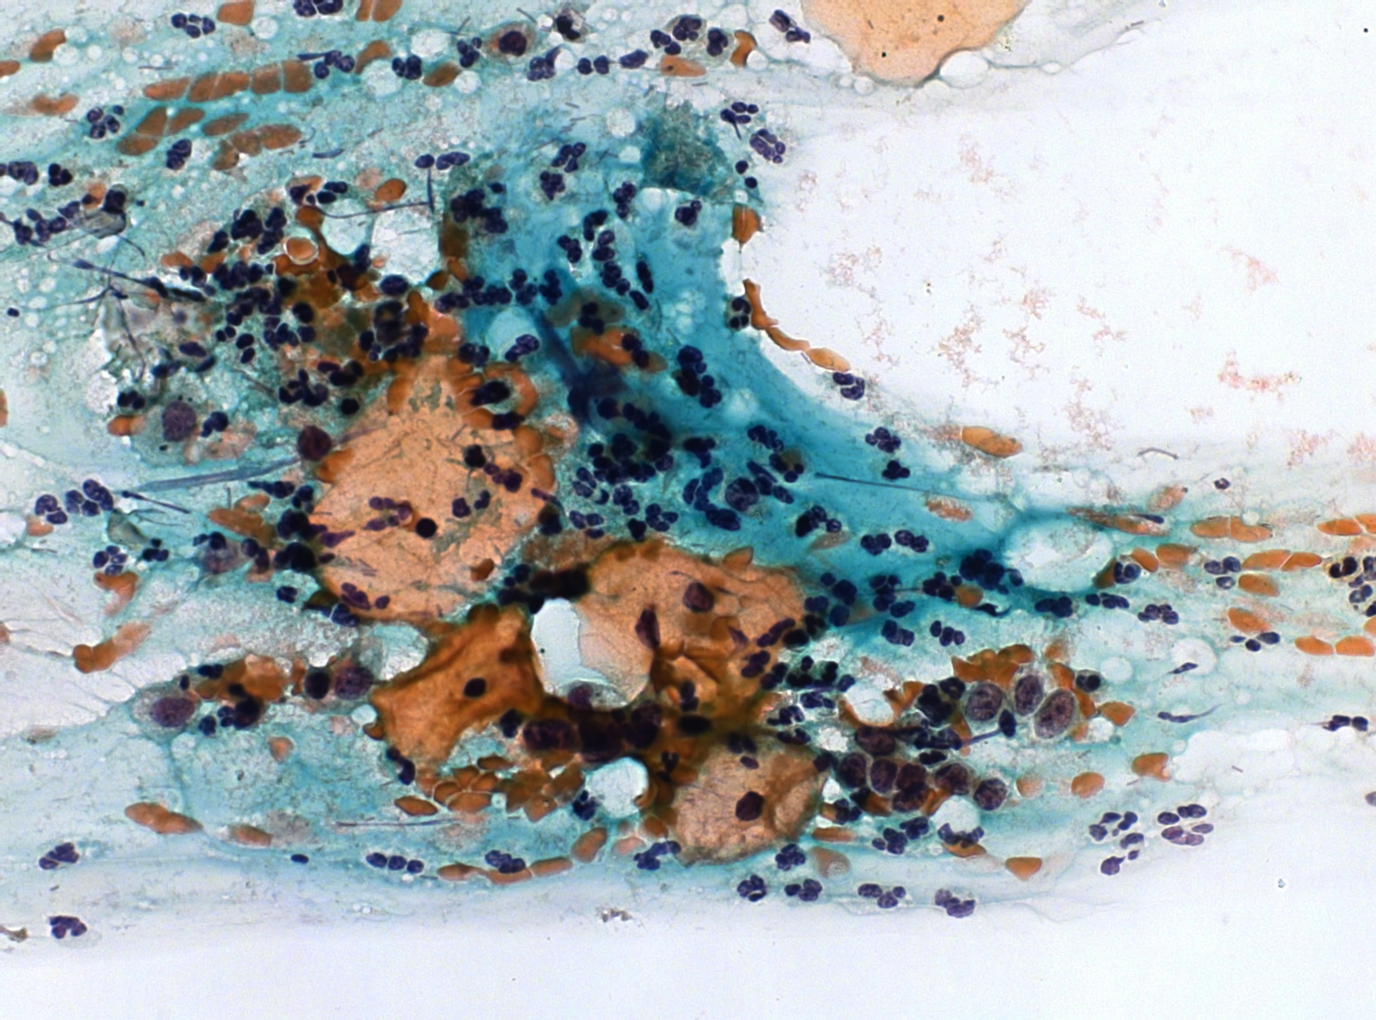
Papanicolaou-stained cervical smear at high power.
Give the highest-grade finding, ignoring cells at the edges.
High-grade range, ASC-H to squamous cell carcinoma.
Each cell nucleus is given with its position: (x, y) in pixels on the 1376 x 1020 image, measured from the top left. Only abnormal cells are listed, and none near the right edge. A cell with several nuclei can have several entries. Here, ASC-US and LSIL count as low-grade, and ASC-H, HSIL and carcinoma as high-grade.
High-grade: (357, 686); (1031, 694); (989, 698); (1050, 713); (645, 716); (536, 734); (558, 734); (638, 734); (872, 734); (852, 766); (887, 770); (906, 773); (959, 778); (993, 793); (908, 796)